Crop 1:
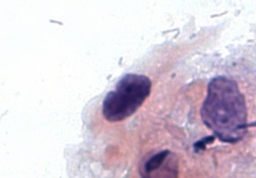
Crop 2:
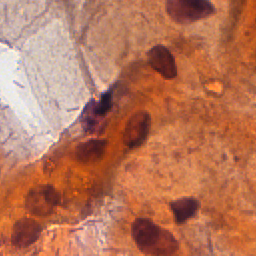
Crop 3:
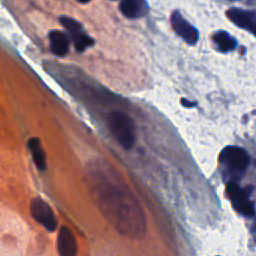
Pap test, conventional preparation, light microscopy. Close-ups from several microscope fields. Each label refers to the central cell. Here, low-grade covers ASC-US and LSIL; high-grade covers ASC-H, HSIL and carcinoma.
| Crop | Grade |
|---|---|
| 1 | low-grade |
| 2 | negative (NILM) |
| 3 | negative (NILM) |